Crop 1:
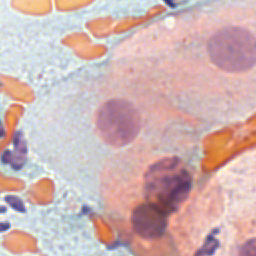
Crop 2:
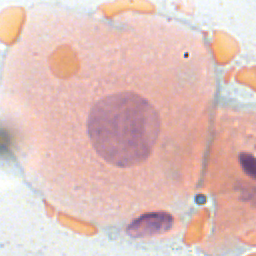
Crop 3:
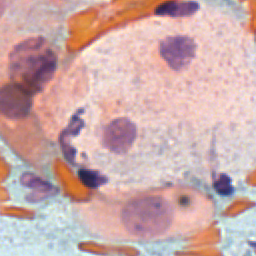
Pap test, conventional preparation, light microscopy.
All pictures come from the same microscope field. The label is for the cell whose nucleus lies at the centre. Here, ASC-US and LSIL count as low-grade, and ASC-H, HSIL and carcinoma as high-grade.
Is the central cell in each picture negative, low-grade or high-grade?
Crop 1: negative for intraepithelial lesion or malignancy (NILM)
Crop 2: atypical or low-grade squamous change (ASC-US or LSIL)
Crop 3: negative for intraepithelial lesion or malignancy (NILM)